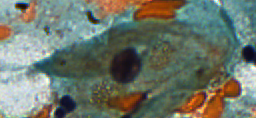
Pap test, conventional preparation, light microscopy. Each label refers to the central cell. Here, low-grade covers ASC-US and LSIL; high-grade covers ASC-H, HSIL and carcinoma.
Grade: negative (NILM)